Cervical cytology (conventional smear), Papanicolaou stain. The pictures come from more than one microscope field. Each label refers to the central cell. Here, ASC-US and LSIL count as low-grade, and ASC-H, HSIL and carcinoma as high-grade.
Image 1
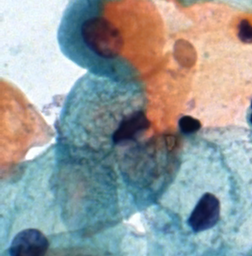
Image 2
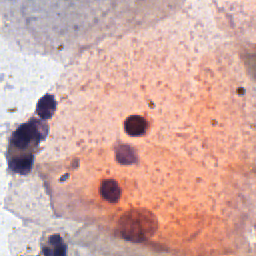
{"image_1": "NILM", "image_2": "NILM"}